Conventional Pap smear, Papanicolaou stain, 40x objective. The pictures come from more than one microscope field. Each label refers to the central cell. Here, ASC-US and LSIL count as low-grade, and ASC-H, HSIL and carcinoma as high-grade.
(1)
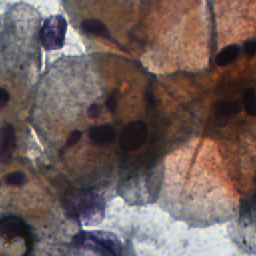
{"grade": "NILM"}
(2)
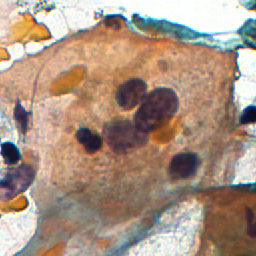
{"grade": "NILM"}